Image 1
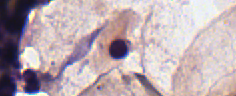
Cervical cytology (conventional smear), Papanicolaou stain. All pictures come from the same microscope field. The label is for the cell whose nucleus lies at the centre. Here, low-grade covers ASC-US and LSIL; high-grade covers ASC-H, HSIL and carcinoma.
Classified as negative (NILM).
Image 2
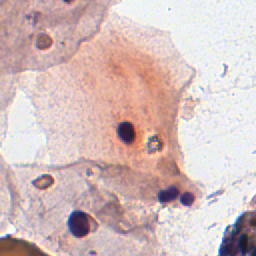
Classified as negative (NILM).
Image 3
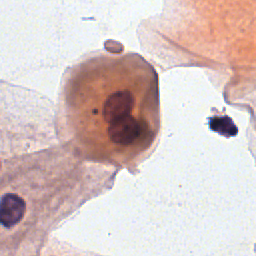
Read as negative (NILM).
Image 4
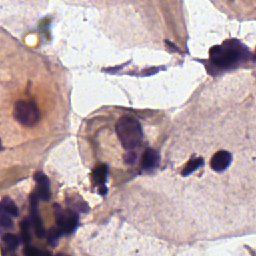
Seen here: negative (NILM).
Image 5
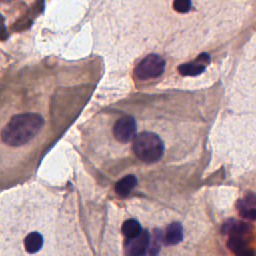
Classified as negative (NILM).
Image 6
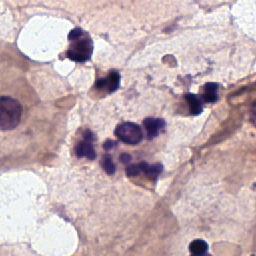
Seen here: negative (NILM).